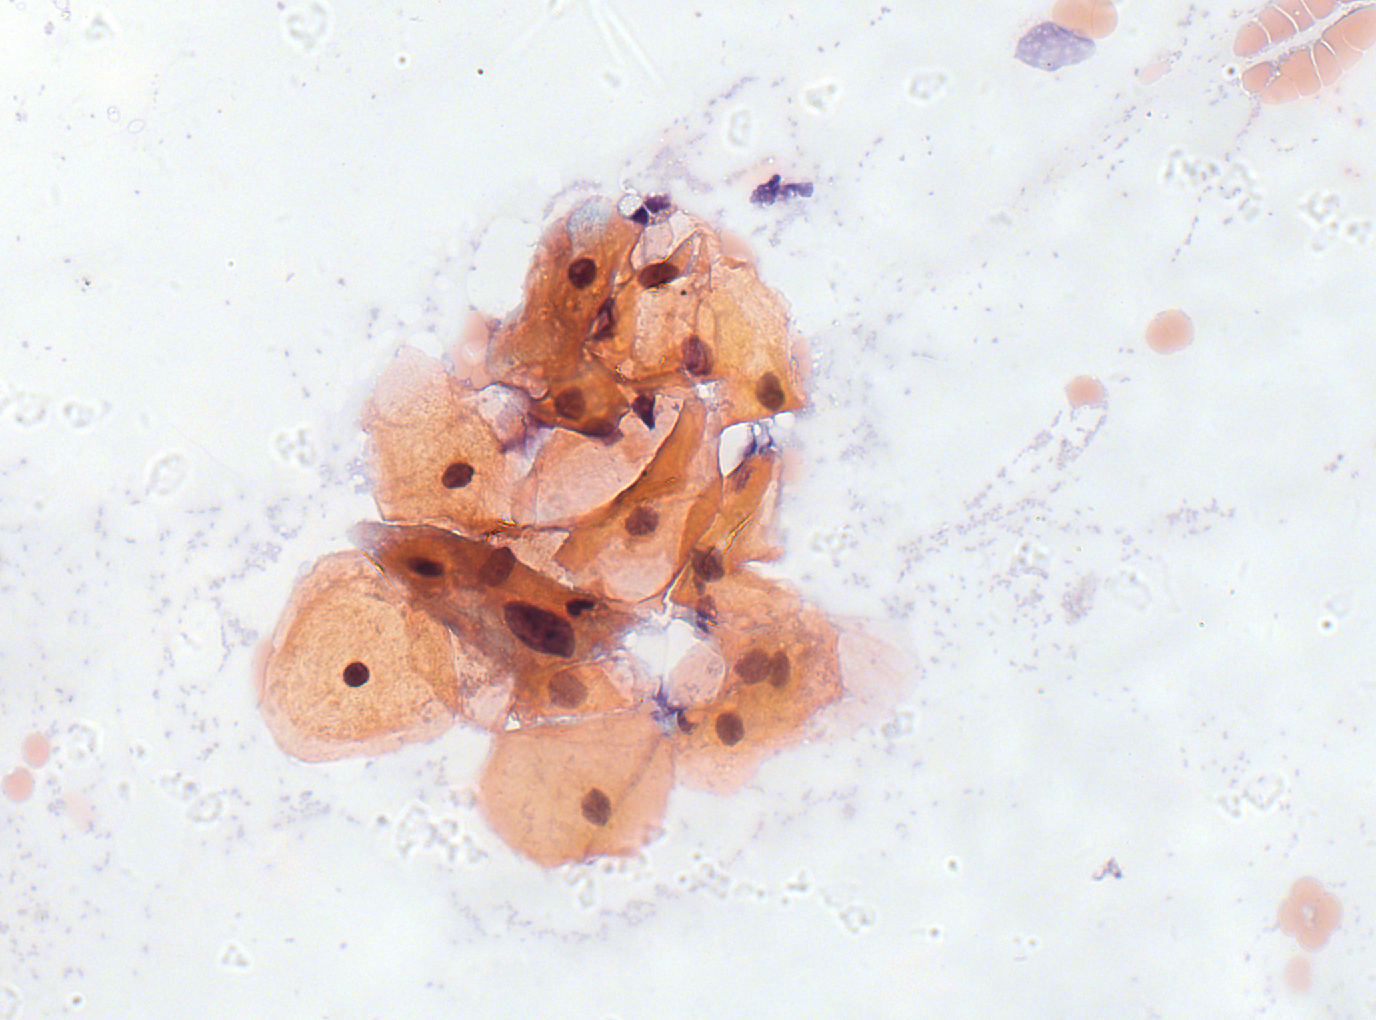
Cervical cytology (conventional smear), Papanicolaou stain.
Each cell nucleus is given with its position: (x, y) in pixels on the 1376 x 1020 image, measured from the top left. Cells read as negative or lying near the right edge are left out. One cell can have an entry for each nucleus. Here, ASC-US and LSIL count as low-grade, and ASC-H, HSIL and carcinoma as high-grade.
- (540, 631): low-grade
Most severe finding listed: low-grade (ASC-US or LSIL).